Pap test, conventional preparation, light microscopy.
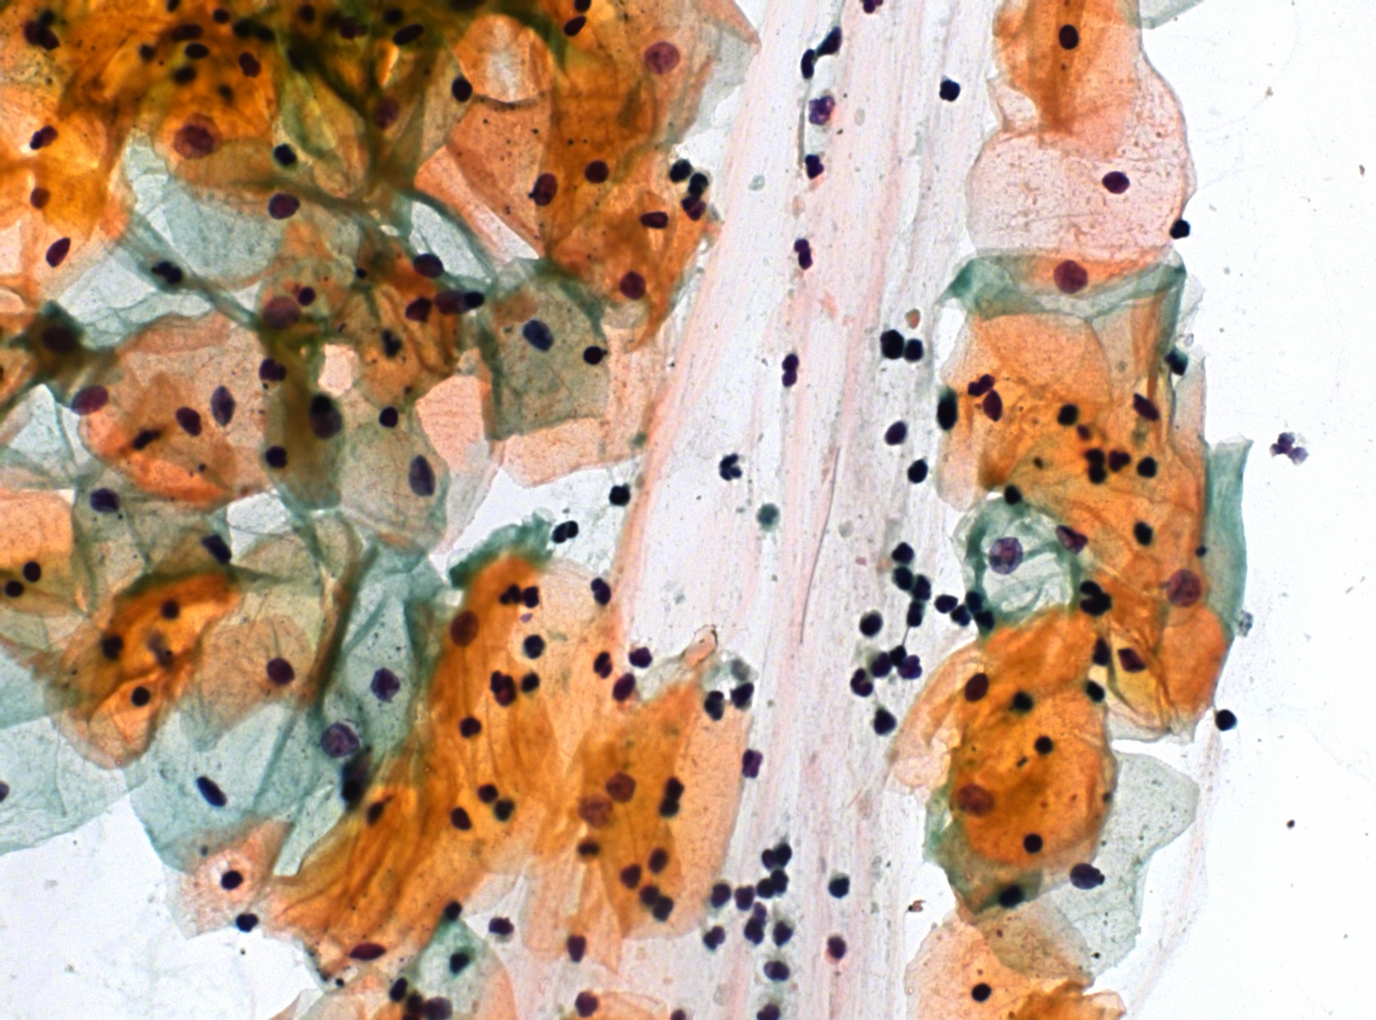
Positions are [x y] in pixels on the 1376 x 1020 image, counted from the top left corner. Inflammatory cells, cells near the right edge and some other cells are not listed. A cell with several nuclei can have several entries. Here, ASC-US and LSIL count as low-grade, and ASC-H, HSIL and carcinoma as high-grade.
NILM: [576 24]; [407 33]; [1069 36]; [662 54]; [463 88]; [391 108]; [209 125]; [191 143]; [598 171]; [1116 180]; [543 187]; [42 195]; [283 200]; [662 219]; [58 247]; [433 266]; [1069 277]; [633 285]; [456 299]; [422 305]; [283 310]; [539 333]; [596 351]; [83 398]; [227 403]; [997 407]; [334 413]; [424 475]; [104 499]; [1071 538]; [220 545]; [1012 555]; [35 566]; [13 587]; [1191 587]; [466 626]; [1133 660]; [276 671]; [387 682]; [972 683]; [504 685]; [143 697]; [339 737]; [1049 747]; [628 784]; [210 792]; [981 798]; [594 806]; [459 817]; [1033 842]; [1084 872]; [230 878]; [365 948]; [985 988]; [437 1008]
Listed nuclei by grade: 55 NILM.
Most severe finding listed: NILM.